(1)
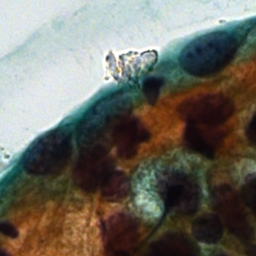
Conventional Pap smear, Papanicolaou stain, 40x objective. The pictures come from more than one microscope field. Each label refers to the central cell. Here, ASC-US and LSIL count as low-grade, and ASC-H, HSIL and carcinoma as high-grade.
{"grade": "high-grade"}
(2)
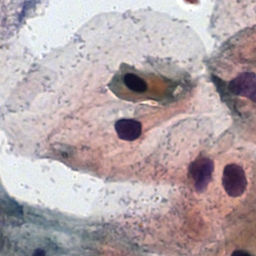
{"grade": "NILM"}
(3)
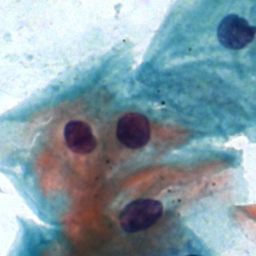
{"grade": "NILM"}
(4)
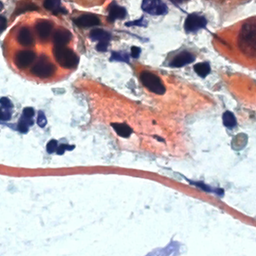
{"grade": "NILM"}